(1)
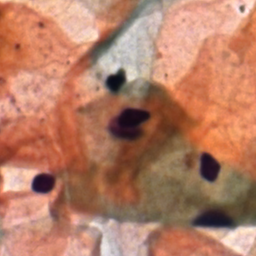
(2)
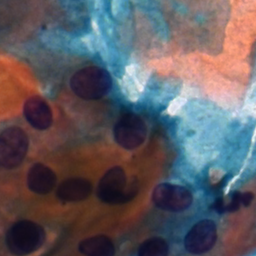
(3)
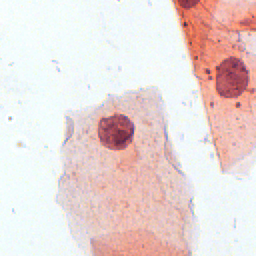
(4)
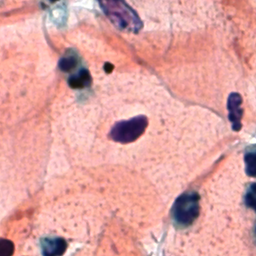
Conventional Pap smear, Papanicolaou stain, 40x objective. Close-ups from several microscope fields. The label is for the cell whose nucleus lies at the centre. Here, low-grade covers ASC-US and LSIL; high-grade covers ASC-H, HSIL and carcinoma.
Image 1: NILM
Image 2: NILM
Image 3: NILM
Image 4: NILM